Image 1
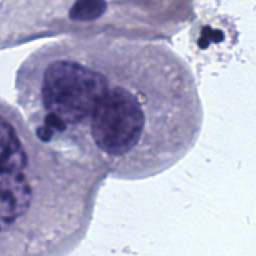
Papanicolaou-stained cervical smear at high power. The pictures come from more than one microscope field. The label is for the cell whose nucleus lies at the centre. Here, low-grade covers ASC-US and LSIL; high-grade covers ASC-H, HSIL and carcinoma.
{"grade": "low-grade"}
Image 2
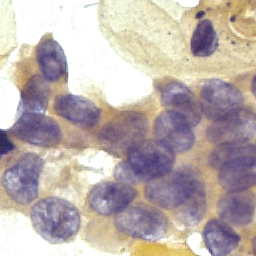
{"grade": "NILM"}
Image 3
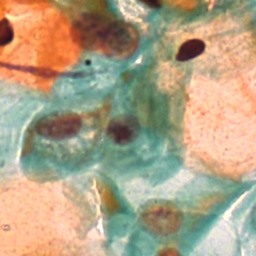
{"grade": "NILM"}